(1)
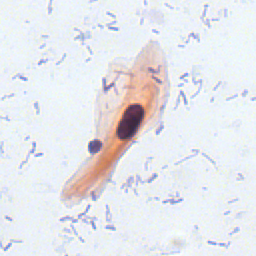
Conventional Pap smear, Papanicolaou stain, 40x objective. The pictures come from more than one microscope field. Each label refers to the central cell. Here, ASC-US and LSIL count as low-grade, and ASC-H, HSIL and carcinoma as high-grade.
Seen here: negative (NILM).
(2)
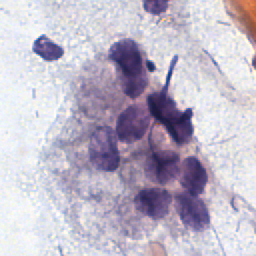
Classified as negative (NILM).
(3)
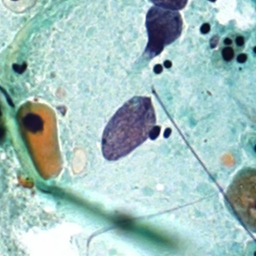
High-grade (ASC-H or worse).
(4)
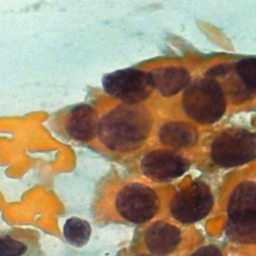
Read as high-grade (ASC-H or worse).
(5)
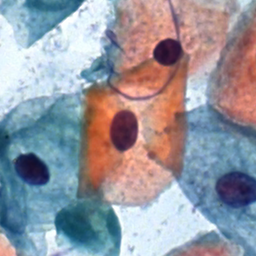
Seen here: negative (NILM).